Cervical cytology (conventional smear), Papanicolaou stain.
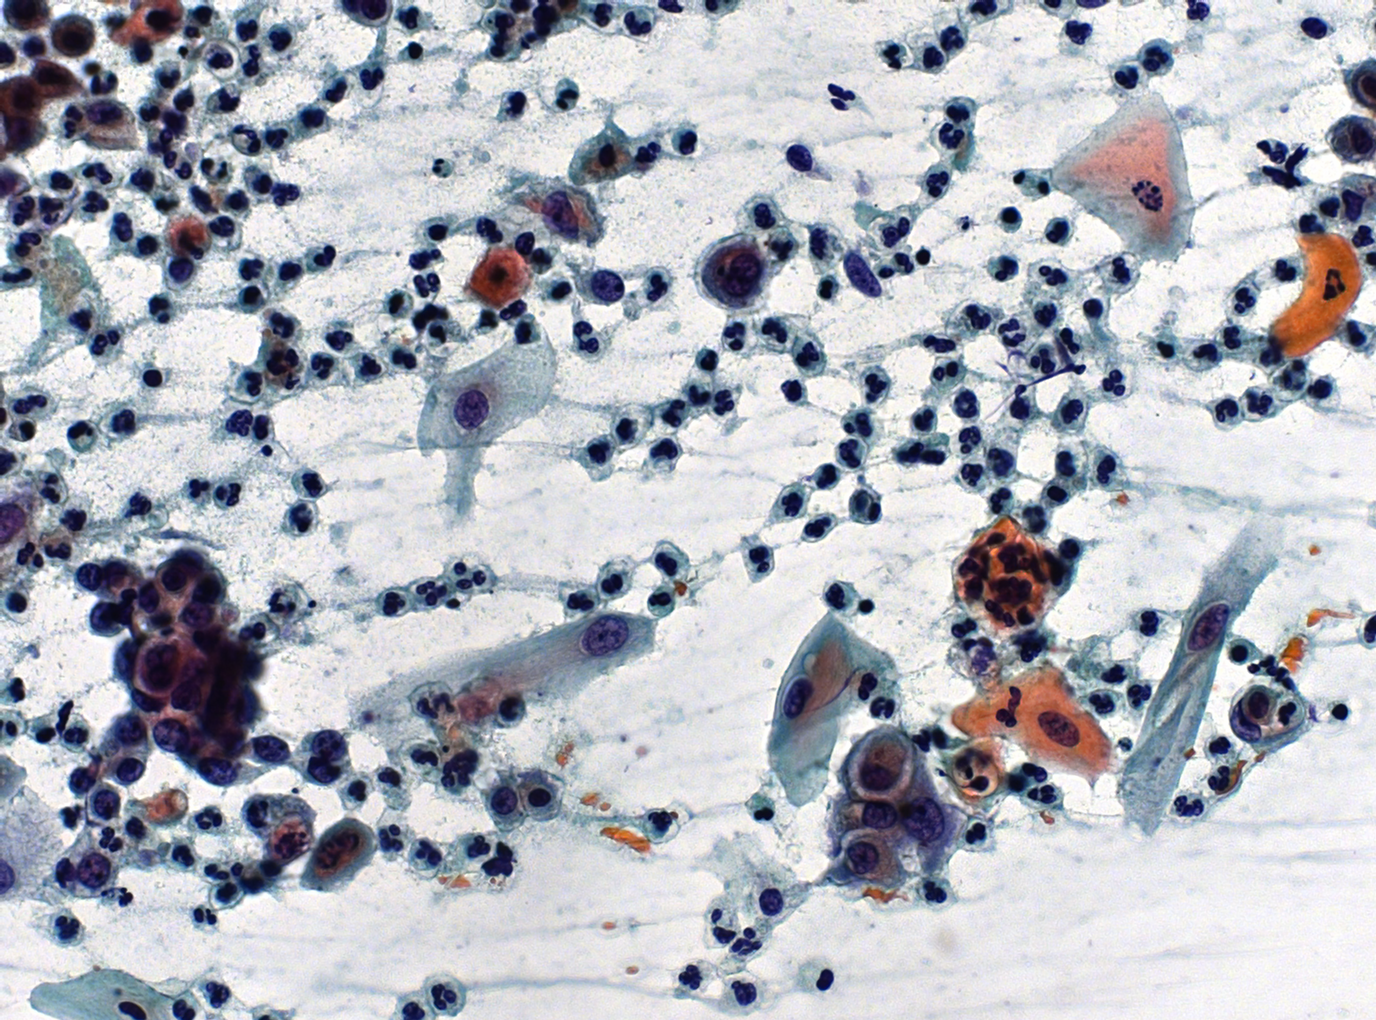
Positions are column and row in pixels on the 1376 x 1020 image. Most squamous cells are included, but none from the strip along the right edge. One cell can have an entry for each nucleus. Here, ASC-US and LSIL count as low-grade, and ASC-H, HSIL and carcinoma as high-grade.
1. High-grade: column 377, row 8
2. High-grade: column 55, row 79
3. High-grade: column 106, row 109
4. High-grade: column 564, row 213
5. High-grade: column 864, row 274
6. High-grade: column 739, row 275
7. High-grade: column 611, row 284
8. Low-grade: column 471, row 411
9. High-grade: column 90, row 571
10. High-grade: column 177, row 576
11. High-grade: column 197, row 615
12. High-grade: column 103, row 616
13. Low-grade: column 1212, row 625
14. Low-grade: column 608, row 633
15. Low-grade: column 795, row 697
16. High-grade: column 1262, row 699
17. High-grade: column 149, row 702
18. Low-grade: column 1058, row 724
19. High-grade: column 1245, row 726
20. High-grade: column 333, row 742
21. High-grade: column 272, row 749
22. High-grade: column 131, row 766
23. High-grade: column 215, row 769
24. High-grade: column 874, row 775
25. High-grade: column 107, row 799
26. High-grade: column 877, row 813
27. High-grade: column 926, row 815
28. High-grade: column 338, row 852
29. High-grade: column 865, row 854
30. High-grade: column 94, row 871
31. Low-grade: column 133, row 1008
Listed nuclei by grade: 25 high-grade and 6 low-grade.
Highest grade among these cells: high-grade squamous abnormality (ASC-H, HSIL or carcinoma).